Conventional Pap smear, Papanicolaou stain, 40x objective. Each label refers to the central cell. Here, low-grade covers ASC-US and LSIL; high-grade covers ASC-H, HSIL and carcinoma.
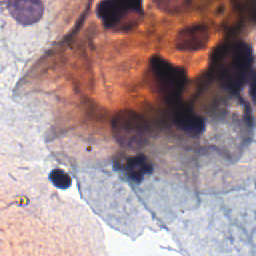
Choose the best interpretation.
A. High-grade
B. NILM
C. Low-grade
C. Low-grade